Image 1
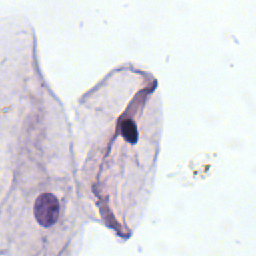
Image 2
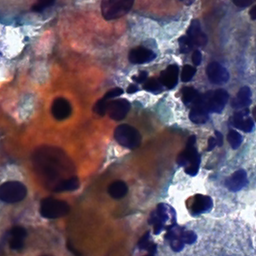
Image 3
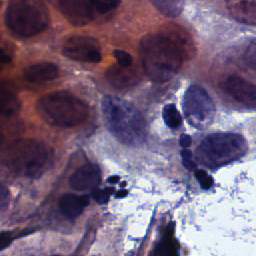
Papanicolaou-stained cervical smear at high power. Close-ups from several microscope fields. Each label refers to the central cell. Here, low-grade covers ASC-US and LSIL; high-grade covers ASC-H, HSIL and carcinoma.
Image 1: negative (NILM)
Image 2: negative (NILM)
Image 3: high-grade